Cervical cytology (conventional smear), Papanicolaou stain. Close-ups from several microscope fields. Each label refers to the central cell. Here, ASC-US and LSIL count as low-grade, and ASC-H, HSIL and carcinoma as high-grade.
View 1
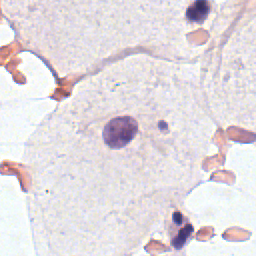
Interpretation: negative (NILM).
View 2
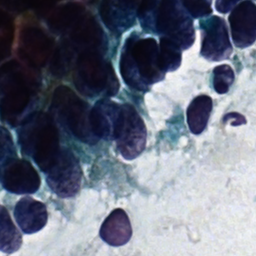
Read as high-grade squamous abnormality (ASC-H, HSIL or carcinoma).
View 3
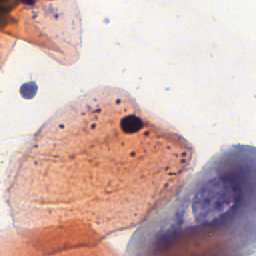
Classified as negative (NILM).
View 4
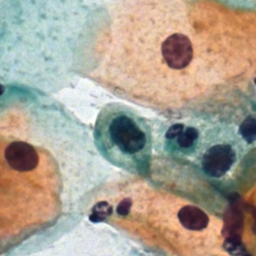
Negative (NILM).
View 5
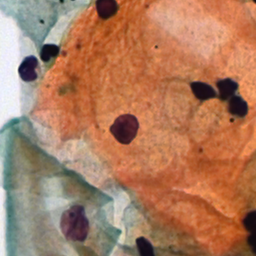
Negative (NILM).